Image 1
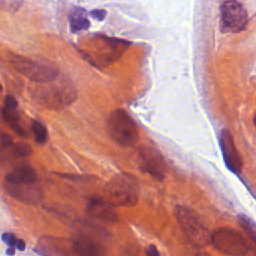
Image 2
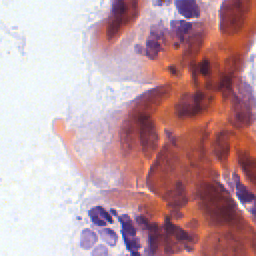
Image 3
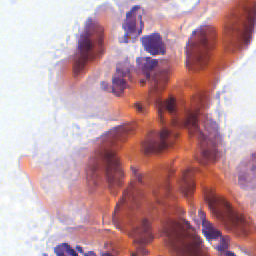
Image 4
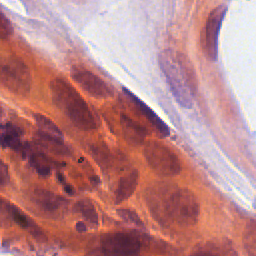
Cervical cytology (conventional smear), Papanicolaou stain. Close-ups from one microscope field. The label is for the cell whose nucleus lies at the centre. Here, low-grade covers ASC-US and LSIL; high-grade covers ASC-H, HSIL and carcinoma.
Image 1: atypical or low-grade squamous change (ASC-US or LSIL)
Image 2: atypical or low-grade squamous change (ASC-US or LSIL)
Image 3: atypical or low-grade squamous change (ASC-US or LSIL)
Image 4: atypical or low-grade squamous change (ASC-US or LSIL)